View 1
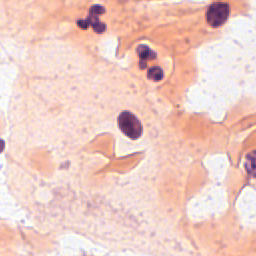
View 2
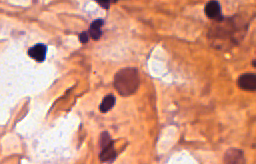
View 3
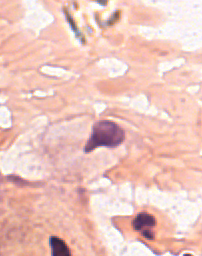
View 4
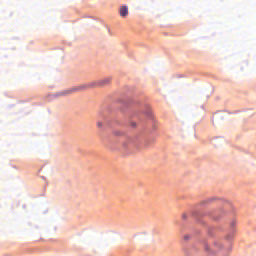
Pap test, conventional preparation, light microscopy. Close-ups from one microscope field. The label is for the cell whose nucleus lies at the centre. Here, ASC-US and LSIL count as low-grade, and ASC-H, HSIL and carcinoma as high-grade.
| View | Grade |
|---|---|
| 1 | negative (NILM) |
| 2 | negative (NILM) |
| 3 | negative (NILM) |
| 4 | low-grade |